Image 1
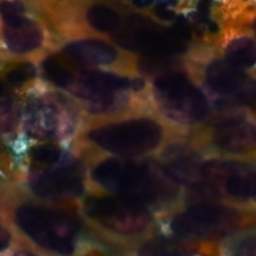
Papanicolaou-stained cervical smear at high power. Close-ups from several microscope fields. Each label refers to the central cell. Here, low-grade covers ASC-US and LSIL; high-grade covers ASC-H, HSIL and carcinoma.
{"grade": "high-grade"}
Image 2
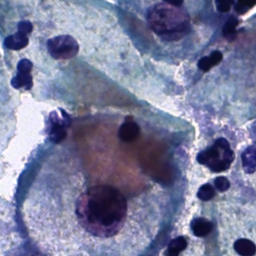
{"grade": "NILM"}
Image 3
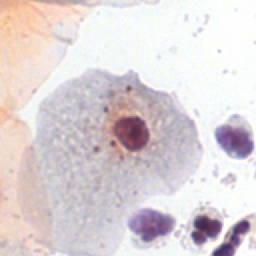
{"grade": "NILM"}
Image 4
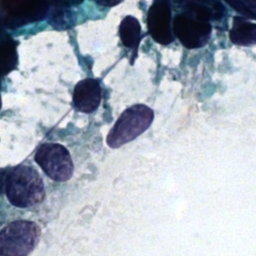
{"grade": "high-grade"}